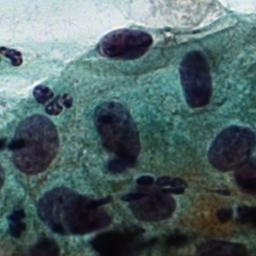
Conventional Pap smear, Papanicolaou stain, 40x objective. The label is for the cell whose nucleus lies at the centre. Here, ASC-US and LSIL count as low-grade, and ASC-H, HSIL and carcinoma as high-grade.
{"grade": "high-grade"}